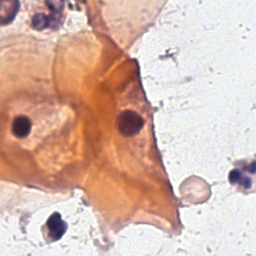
Conventional Pap smear, Papanicolaou stain, 40x objective.
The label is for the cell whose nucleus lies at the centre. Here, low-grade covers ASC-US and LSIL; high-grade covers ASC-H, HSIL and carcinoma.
Classified as negative (NILM).